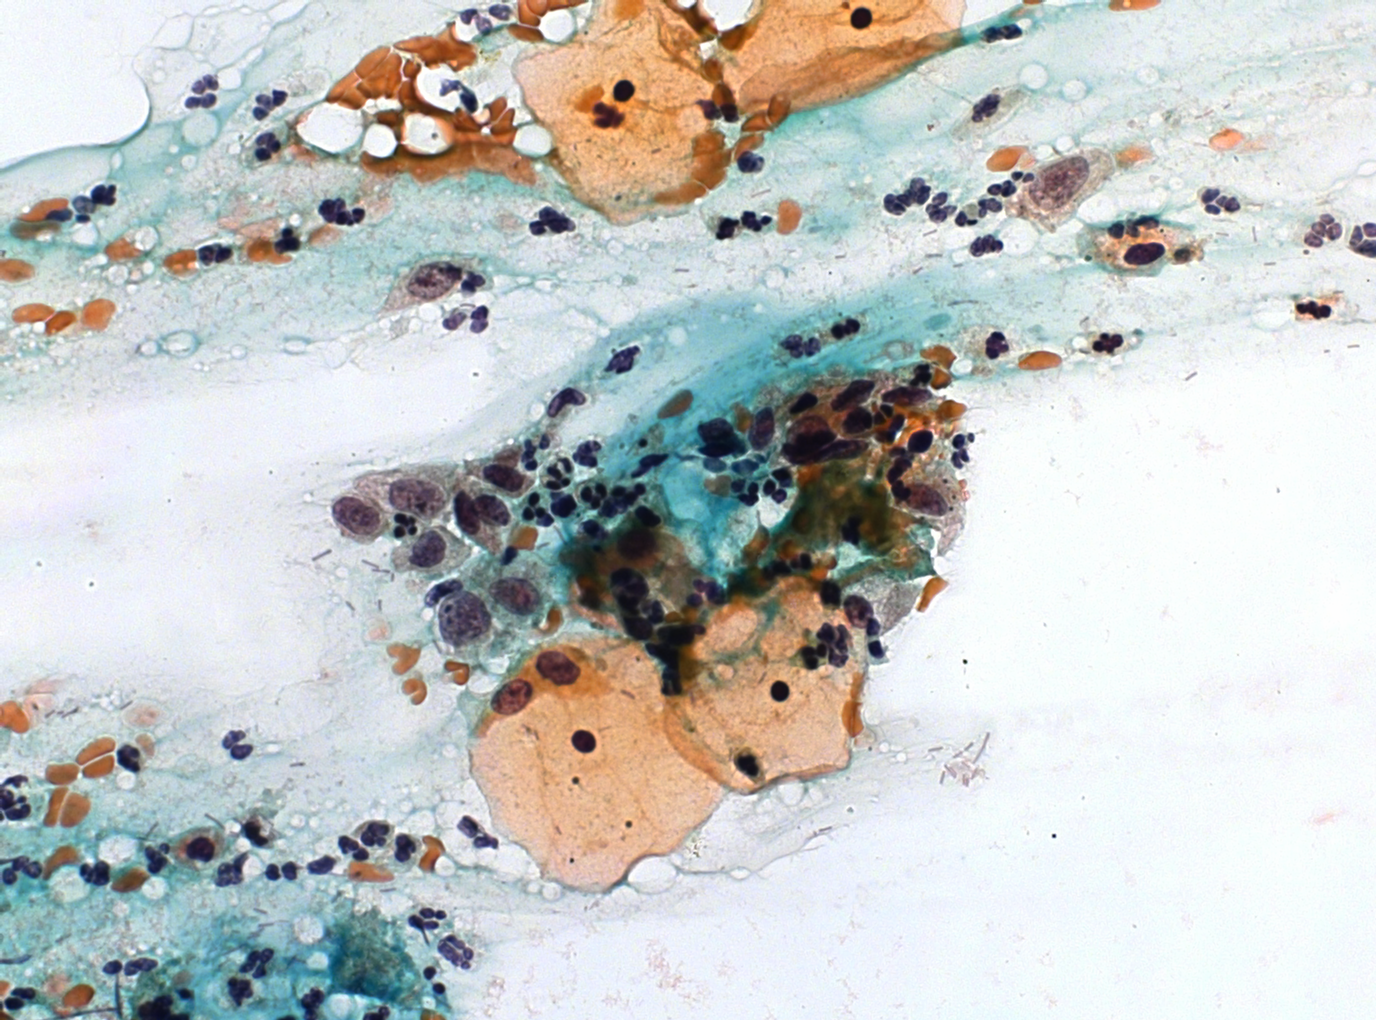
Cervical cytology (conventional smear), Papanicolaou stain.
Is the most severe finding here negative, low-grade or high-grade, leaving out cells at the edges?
High-grade squamous abnormality (ASC-H, HSIL or carcinoma).
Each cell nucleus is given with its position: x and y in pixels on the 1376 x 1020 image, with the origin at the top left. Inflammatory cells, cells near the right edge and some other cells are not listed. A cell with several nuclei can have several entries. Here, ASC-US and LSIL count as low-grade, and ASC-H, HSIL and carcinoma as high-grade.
1. NILM: x=864, y=17
2. NILM: x=624, y=91
3. High-grade: x=1063, y=177
4. Low-grade: x=1143, y=253
5. High-grade: x=435, y=277
6. High-grade: x=858, y=390
7. High-grade: x=903, y=393
8. High-grade: x=805, y=399
9. High-grade: x=764, y=433
10. High-grade: x=500, y=480
11. High-grade: x=922, y=495
12. High-grade: x=418, y=498
13. High-grade: x=495, y=505
14. High-grade: x=467, y=508
15. High-grade: x=357, y=515
16. NILM: x=803, y=521
17. NILM: x=636, y=540
18. High-grade: x=429, y=547
19. NILM: x=630, y=580
20. High-grade: x=522, y=589
21. NILM: x=860, y=610
22. High-grade: x=469, y=619
23. High-grade: x=557, y=665
24. NILM: x=779, y=691
25. High-grade: x=514, y=692
26. NILM: x=579, y=739
Listed nuclei by grade: 17 high-grade, 8 NILM and 1 low-grade.